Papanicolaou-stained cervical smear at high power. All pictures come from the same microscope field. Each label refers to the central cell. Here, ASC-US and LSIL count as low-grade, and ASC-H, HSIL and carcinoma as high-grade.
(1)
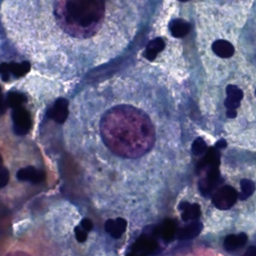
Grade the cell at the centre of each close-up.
Interpretation: atypical or low-grade squamous change (ASC-US or LSIL).
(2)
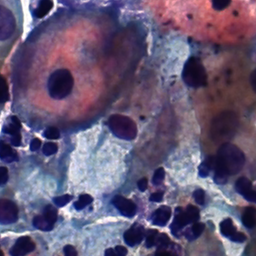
Read as negative for intraepithelial lesion or malignancy (NILM).
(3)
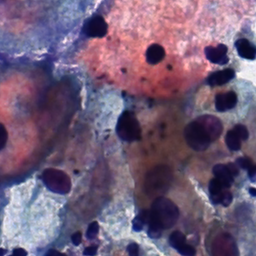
Seen here: negative for intraepithelial lesion or malignancy (NILM).
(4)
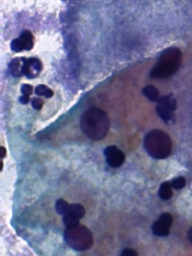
Interpretation: negative for intraepithelial lesion or malignancy (NILM).
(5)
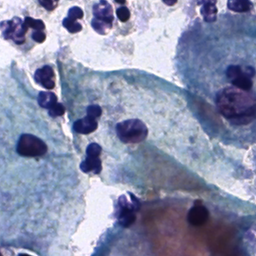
Classified as negative for intraepithelial lesion or malignancy (NILM).
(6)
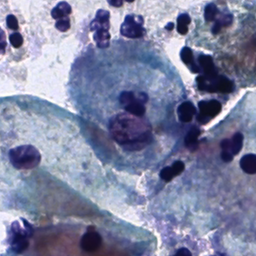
Classified as negative for intraepithelial lesion or malignancy (NILM).